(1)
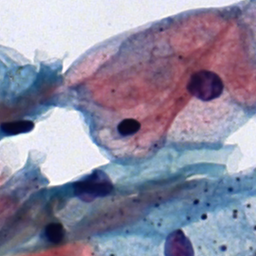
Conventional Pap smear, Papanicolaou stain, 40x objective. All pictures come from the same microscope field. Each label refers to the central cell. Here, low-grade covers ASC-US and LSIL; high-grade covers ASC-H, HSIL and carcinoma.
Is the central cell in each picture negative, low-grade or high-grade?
Interpretation: NILM.
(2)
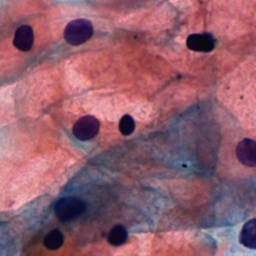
Classified as NILM.
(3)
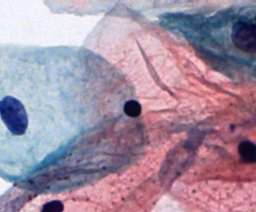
Read as NILM.
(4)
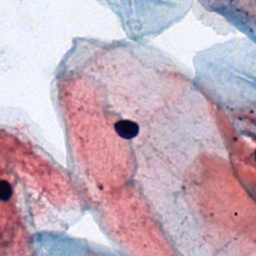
NILM.
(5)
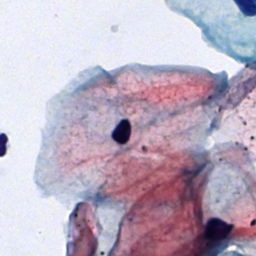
Interpretation: NILM.